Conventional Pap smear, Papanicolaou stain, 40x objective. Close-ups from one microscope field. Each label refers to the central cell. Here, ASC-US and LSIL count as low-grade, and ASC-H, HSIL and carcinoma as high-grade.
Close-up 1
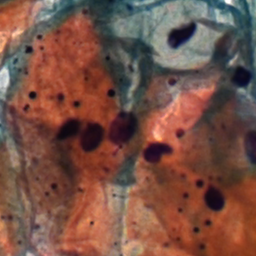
{"grade": "NILM"}
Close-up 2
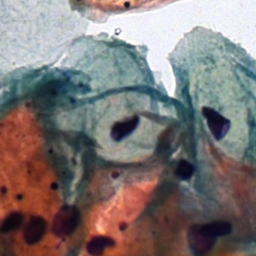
{"grade": "NILM"}